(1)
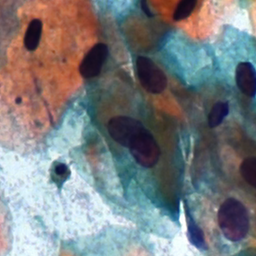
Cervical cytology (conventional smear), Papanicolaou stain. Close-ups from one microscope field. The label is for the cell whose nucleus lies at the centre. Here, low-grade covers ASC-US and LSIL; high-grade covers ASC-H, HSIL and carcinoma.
{"grade": "NILM"}
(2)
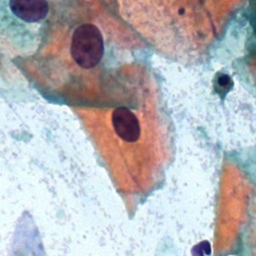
{"grade": "NILM"}
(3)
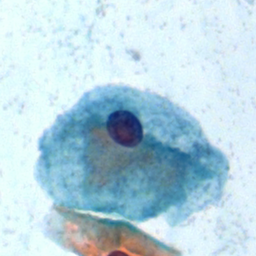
{"grade": "NILM"}